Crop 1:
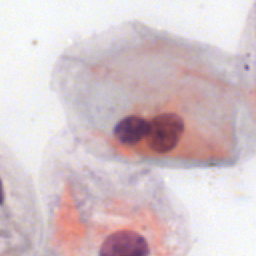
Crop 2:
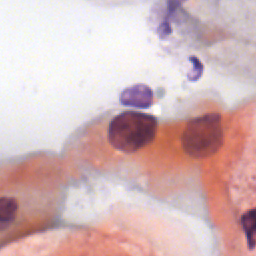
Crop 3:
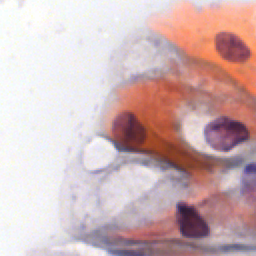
Conventional Pap smear, Papanicolaou stain, 40x objective.
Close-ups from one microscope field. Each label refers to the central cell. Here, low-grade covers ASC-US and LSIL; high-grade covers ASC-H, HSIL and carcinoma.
Crop 1: NILM
Crop 2: low-grade (ASC-US or LSIL)
Crop 3: NILM